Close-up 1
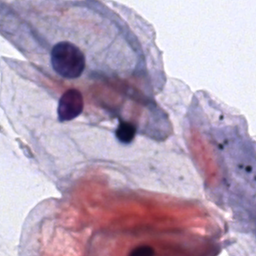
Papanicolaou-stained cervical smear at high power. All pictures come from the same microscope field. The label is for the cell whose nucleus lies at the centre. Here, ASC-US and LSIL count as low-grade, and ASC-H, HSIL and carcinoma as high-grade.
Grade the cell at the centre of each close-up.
Read as NILM.
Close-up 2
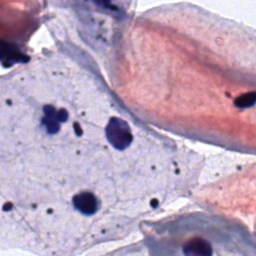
Interpretation: NILM.
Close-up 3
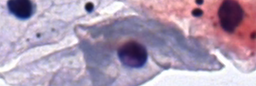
NILM.
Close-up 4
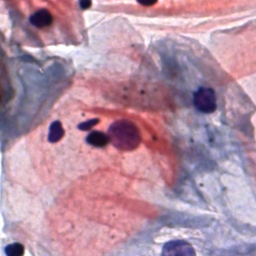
Seen here: NILM.
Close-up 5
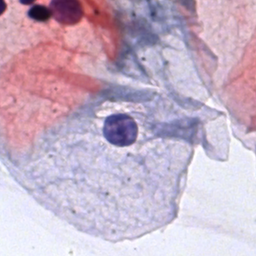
Seen here: NILM.
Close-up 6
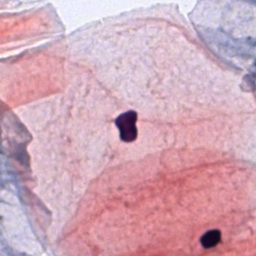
Read as NILM.